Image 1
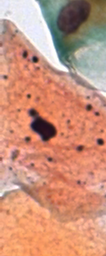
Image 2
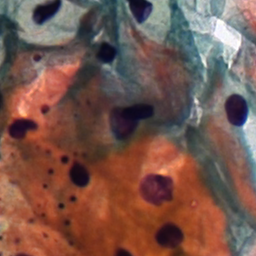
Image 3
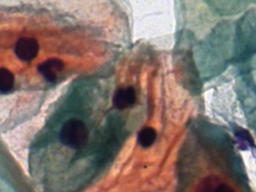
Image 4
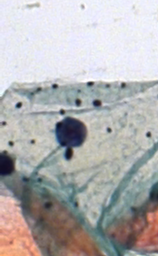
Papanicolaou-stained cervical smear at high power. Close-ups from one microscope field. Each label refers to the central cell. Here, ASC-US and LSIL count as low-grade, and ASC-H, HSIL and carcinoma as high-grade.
{"image_1": "NILM", "image_2": "NILM", "image_3": "NILM", "image_4": "NILM"}